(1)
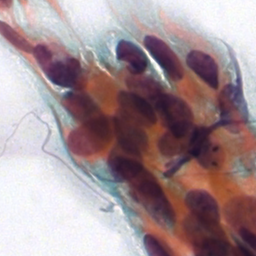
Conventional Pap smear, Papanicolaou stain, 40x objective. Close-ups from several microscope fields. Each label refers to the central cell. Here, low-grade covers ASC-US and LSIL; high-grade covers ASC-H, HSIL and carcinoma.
Interpretation: high-grade (ASC-H or worse).
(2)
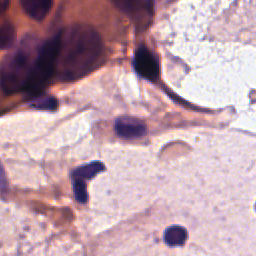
NILM.
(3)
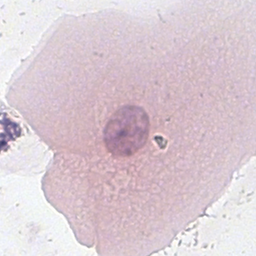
Interpretation: NILM.
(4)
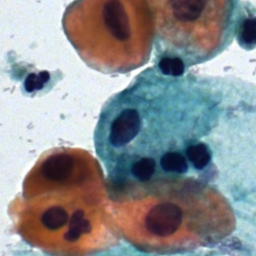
Read as NILM.